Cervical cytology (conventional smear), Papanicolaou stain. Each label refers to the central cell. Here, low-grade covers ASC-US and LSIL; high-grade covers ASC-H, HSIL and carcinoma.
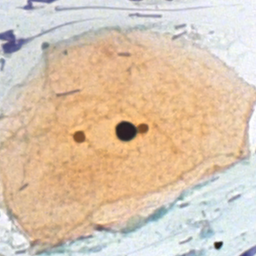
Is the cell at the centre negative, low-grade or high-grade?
Read as negative (NILM).